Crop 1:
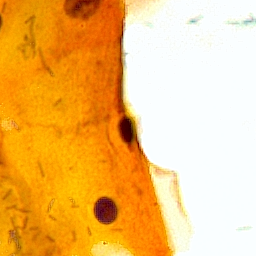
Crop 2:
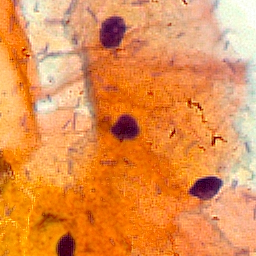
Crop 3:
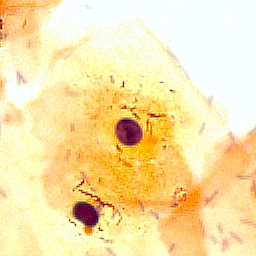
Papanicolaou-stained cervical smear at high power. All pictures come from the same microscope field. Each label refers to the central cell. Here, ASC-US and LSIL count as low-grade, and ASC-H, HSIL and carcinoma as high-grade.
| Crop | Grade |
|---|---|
| 1 | negative for intraepithelial lesion or malignancy (NILM) |
| 2 | negative for intraepithelial lesion or malignancy (NILM) |
| 3 | negative for intraepithelial lesion or malignancy (NILM) |